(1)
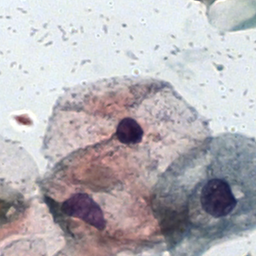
Cervical cytology (conventional smear), Papanicolaou stain.
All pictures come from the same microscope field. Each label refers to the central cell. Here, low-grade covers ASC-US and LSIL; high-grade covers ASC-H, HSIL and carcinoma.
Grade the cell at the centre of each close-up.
Seen here: negative for intraepithelial lesion or malignancy (NILM).
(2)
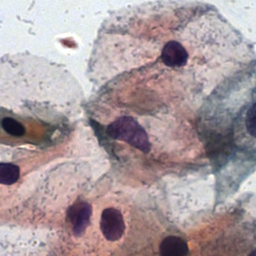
Classified as atypical or low-grade squamous change (ASC-US or LSIL).
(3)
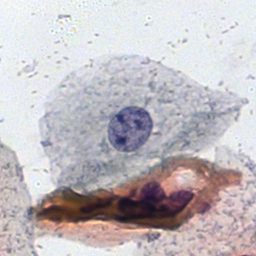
Interpretation: atypical or low-grade squamous change (ASC-US or LSIL).
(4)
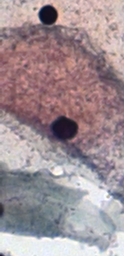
Read as negative for intraepithelial lesion or malignancy (NILM).
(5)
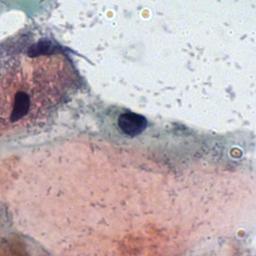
Classified as negative for intraepithelial lesion or malignancy (NILM).
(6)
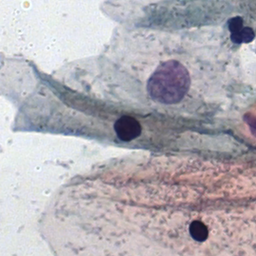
Classified as negative for intraepithelial lesion or malignancy (NILM).